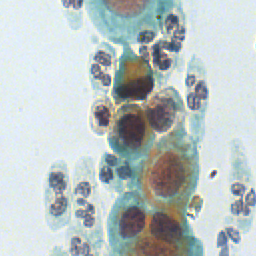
Cervical cytology (conventional smear), Papanicolaou stain.
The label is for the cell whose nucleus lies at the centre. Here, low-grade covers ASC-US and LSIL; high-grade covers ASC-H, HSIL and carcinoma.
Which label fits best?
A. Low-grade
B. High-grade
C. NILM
B. High-grade